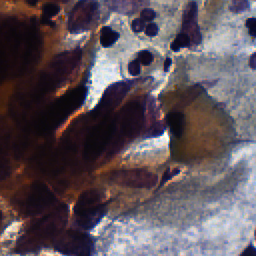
Conventional Pap smear, Papanicolaou stain, 40x objective.
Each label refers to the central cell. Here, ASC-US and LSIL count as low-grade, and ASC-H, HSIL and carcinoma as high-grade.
Classified as high-grade (ASC-H or worse).